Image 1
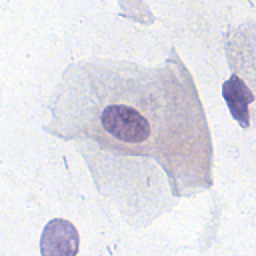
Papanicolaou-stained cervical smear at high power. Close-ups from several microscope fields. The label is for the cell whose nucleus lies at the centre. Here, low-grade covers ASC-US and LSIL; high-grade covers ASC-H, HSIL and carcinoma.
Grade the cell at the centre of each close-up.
NILM.
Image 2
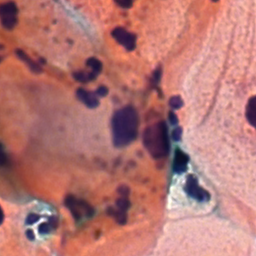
NILM.
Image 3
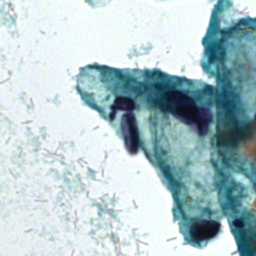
Seen here: NILM.
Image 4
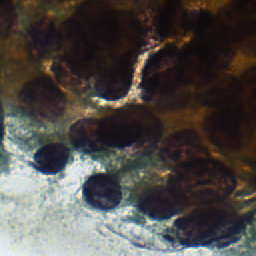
Interpretation: high-grade range, ASC-H to squamous cell carcinoma.
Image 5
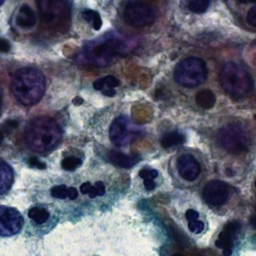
Read as high-grade range, ASC-H to squamous cell carcinoma.
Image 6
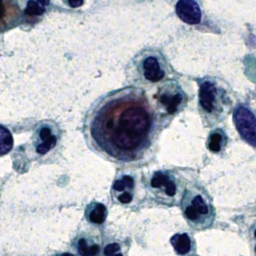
Seen here: high-grade range, ASC-H to squamous cell carcinoma.
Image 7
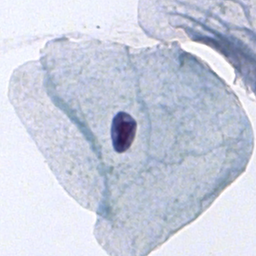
NILM.
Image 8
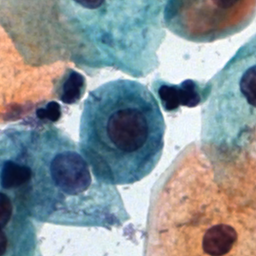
Read as NILM.